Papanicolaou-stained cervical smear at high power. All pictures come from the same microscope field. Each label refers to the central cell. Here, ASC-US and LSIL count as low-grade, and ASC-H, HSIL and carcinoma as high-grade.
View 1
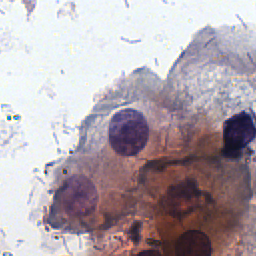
Grade: low-grade range, ASC-US to LSIL
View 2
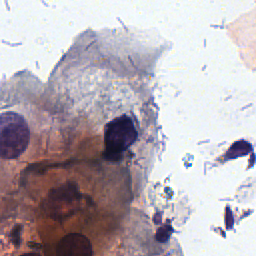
Grade: low-grade range, ASC-US to LSIL
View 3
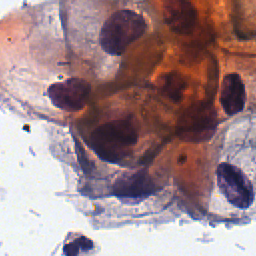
Grade: low-grade range, ASC-US to LSIL